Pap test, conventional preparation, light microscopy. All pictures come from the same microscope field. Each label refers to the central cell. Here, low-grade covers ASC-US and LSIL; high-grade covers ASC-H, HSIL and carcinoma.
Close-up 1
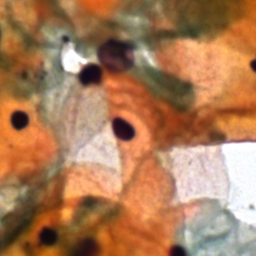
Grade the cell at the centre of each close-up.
Classified as negative (NILM).
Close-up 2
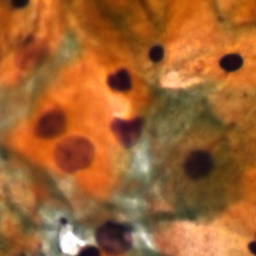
Interpretation: negative (NILM).